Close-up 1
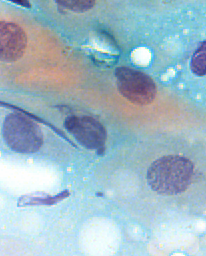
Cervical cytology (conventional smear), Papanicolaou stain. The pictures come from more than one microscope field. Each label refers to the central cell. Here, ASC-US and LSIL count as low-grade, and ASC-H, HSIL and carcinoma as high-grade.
{"grade": "NILM"}
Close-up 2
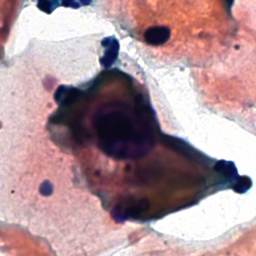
{"grade": "low-grade"}
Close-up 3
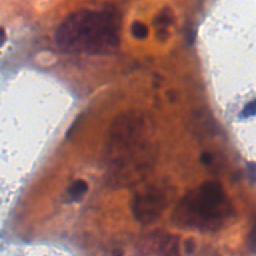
{"grade": "low-grade"}
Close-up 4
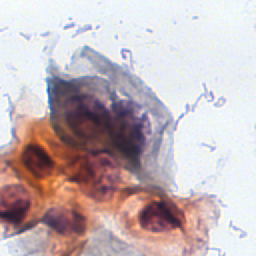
{"grade": "low-grade"}